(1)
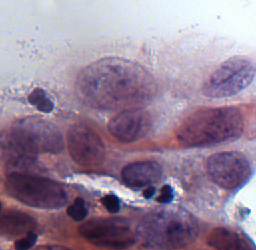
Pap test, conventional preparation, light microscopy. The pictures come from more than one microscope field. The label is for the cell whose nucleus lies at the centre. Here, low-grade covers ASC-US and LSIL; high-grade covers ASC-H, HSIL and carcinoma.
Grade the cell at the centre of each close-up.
Interpretation: high-grade (ASC-H or worse).
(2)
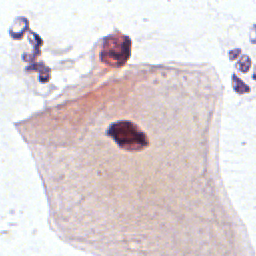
Interpretation: negative (NILM).
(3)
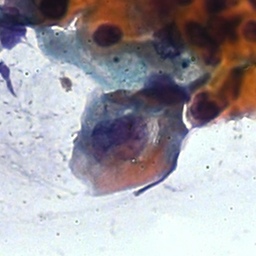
Interpretation: low-grade range, ASC-US to LSIL.